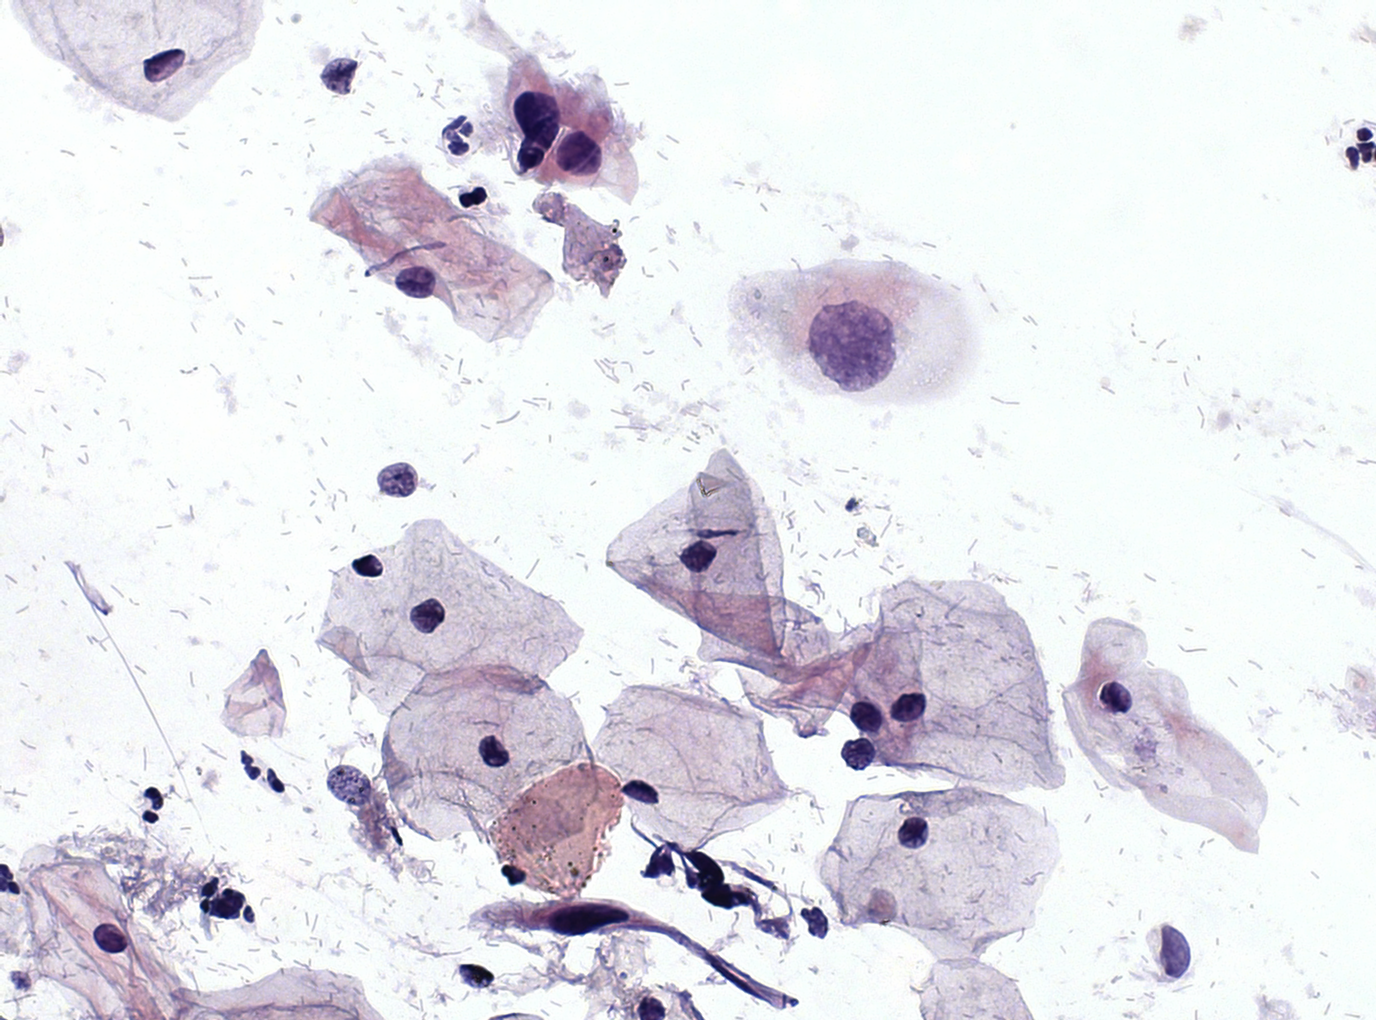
Cervical cytology (conventional smear), Papanicolaou stain.
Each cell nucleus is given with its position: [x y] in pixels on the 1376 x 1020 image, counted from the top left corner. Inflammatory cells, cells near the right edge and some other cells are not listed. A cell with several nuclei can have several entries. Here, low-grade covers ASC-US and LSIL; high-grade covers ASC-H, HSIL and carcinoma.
1. NILM: [159 62]
2. Low-grade: [535 110]
3. Low-grade: [580 152]
4. NILM: [408 281]
5. Low-grade: [852 345]
6. NILM: [695 558]
7. NILM: [428 616]
8. NILM: [1119 700]
9. NILM: [913 705]
10. NILM: [870 713]
11. NILM: [497 751]
12. NILM: [642 790]
13. NILM: [917 827]
14. Low-grade: [585 916]
15. NILM: [109 933]
Listed nuclei by grade: 11 NILM and 4 low-grade.
Most severe finding listed: atypical or low-grade squamous change (ASC-US or LSIL).